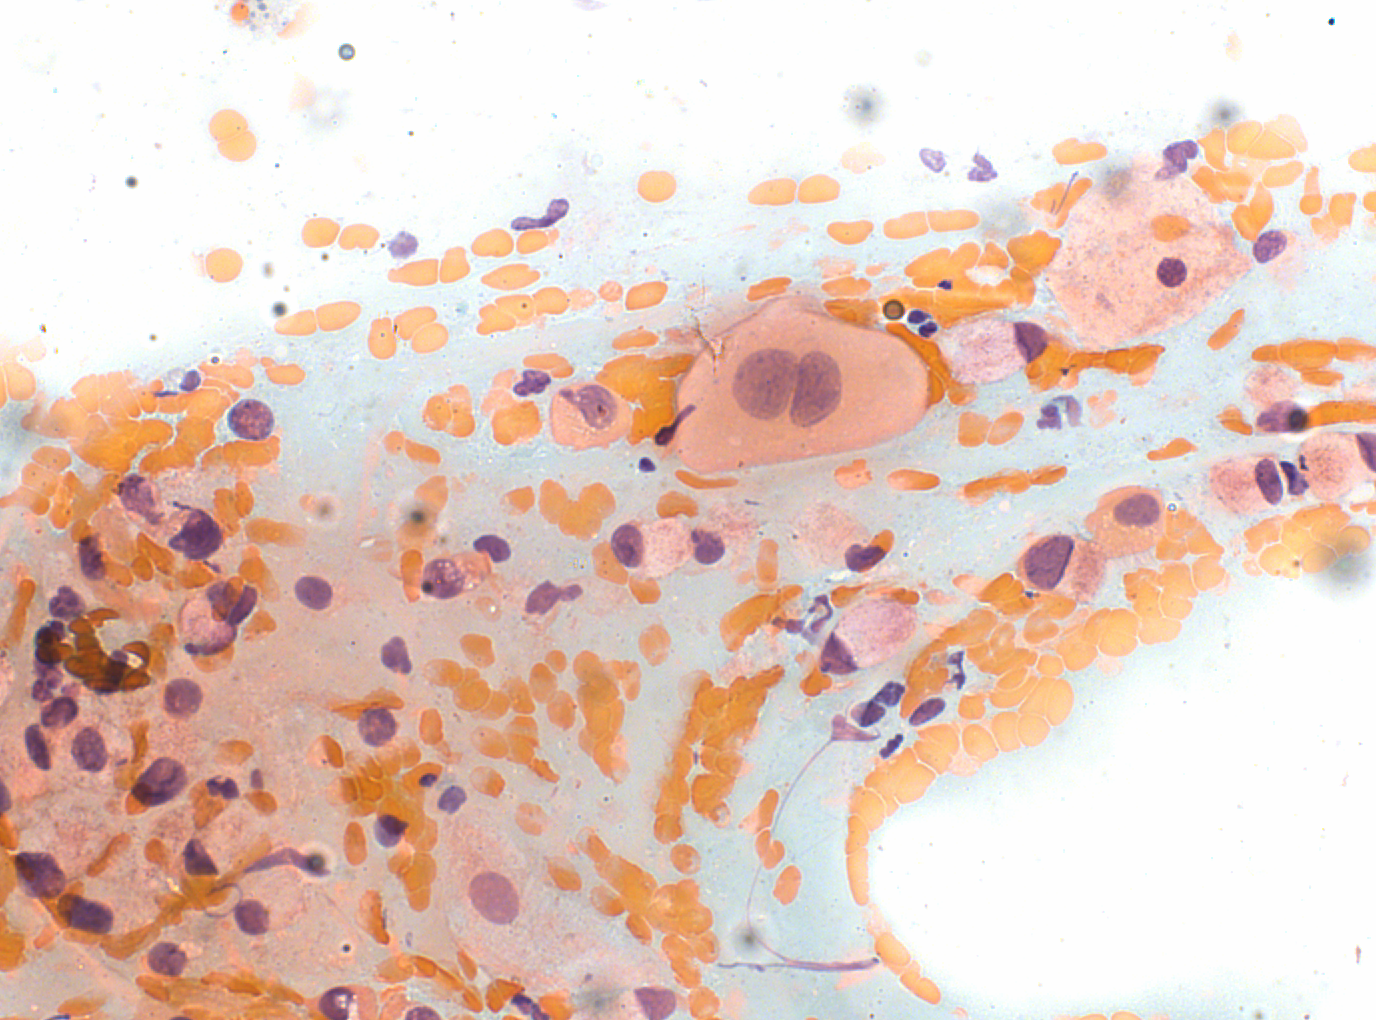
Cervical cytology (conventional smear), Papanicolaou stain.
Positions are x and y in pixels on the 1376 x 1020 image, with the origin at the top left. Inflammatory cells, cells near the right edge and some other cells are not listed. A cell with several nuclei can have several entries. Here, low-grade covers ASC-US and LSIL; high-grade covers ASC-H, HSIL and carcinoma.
NILM at x=1175, y=275
NILM at x=1028, y=334
Low-grade at x=775, y=389
Low-grade at x=819, y=394
NILM at x=593, y=415
NILM at x=1137, y=505
NILM at x=193, y=534
NILM at x=630, y=537
NILM at x=205, y=545
NILM at x=704, y=546
NILM at x=94, y=555
NILM at x=1047, y=556
NILM at x=449, y=577
NILM at x=843, y=653
NILM at x=193, y=698
NILM at x=57, y=715
NILM at x=44, y=747
NILM at x=83, y=749
NILM at x=150, y=789
NILM at x=203, y=863
NILM at x=39, y=872
NILM at x=498, y=898
NILM at x=263, y=913
NILM at x=92, y=919
NILM at x=164, y=958
Listed nuclei by grade: 23 NILM and 2 low-grade.
Most severe finding listed: low-grade (ASC-US or LSIL).